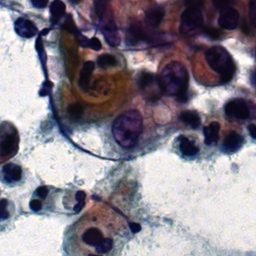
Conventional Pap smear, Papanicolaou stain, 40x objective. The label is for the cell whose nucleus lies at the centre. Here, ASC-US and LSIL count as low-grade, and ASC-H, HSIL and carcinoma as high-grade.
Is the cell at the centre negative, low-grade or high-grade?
Interpretation: high-grade (ASC-H or worse).